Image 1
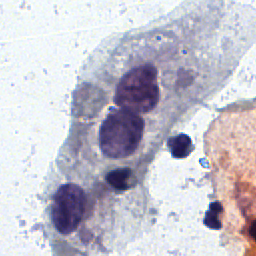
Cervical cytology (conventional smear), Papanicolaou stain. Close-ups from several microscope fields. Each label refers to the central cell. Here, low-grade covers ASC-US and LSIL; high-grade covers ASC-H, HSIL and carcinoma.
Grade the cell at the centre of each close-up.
Read as low-grade.
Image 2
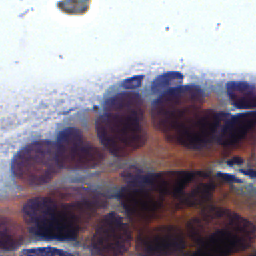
Interpretation: high-grade (ASC-H or worse).
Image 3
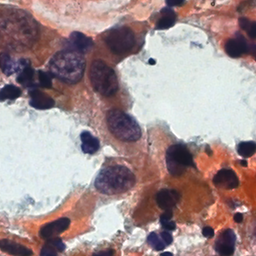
High-grade (ASC-H or worse).
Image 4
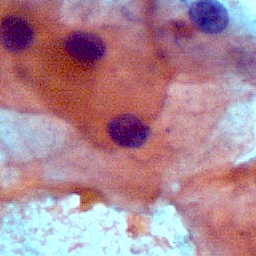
Interpretation: negative (NILM).
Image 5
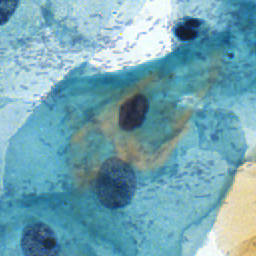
Negative (NILM).
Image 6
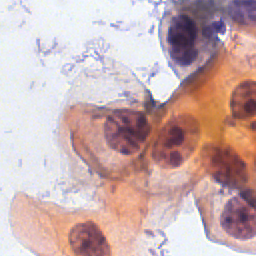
Classified as low-grade.
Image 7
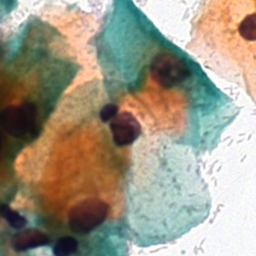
Read as negative (NILM).
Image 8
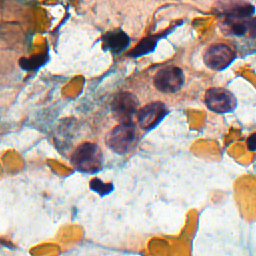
Read as negative (NILM).